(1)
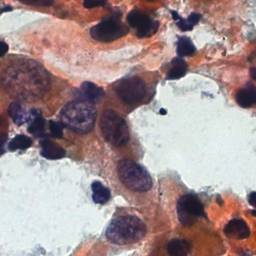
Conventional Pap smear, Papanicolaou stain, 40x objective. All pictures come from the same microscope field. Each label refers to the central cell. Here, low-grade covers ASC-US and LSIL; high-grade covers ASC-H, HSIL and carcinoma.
Seen here: high-grade.
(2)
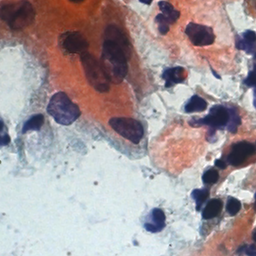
Read as high-grade.
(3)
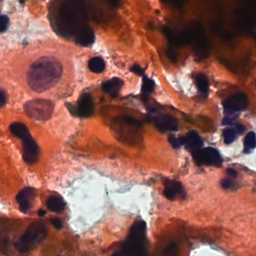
Interpretation: negative for intraepithelial lesion or malignancy (NILM).